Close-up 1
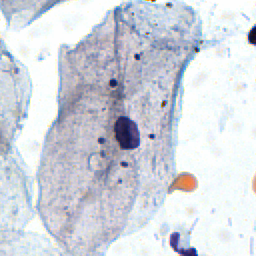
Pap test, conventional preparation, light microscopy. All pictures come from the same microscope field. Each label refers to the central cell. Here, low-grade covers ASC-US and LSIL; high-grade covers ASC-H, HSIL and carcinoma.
{"grade": "NILM"}
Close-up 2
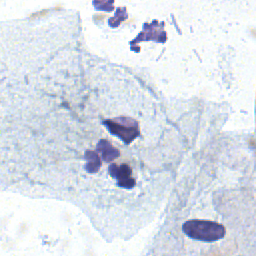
{"grade": "NILM"}
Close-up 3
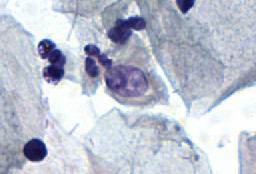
{"grade": "NILM"}